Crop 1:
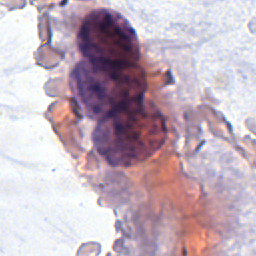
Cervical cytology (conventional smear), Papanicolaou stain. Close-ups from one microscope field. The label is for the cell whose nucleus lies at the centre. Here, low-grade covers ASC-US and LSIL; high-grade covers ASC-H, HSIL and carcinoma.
Low-grade.
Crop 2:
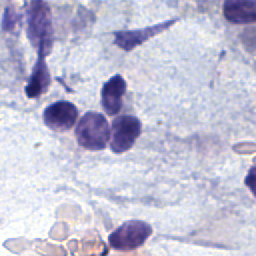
NILM.